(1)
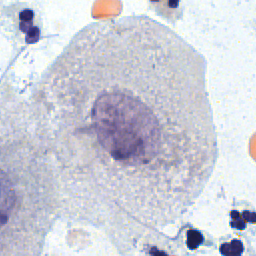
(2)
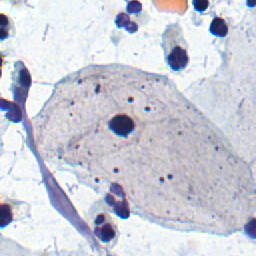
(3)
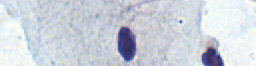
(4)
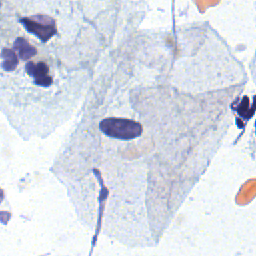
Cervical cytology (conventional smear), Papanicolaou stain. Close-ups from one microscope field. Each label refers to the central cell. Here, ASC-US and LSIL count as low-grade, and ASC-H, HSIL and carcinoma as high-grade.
Image 1: low-grade range, ASC-US to LSIL
Image 2: negative (NILM)
Image 3: negative (NILM)
Image 4: negative (NILM)